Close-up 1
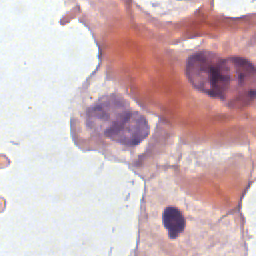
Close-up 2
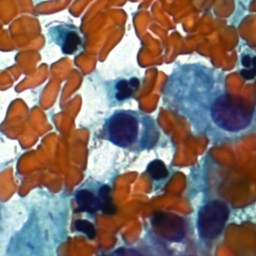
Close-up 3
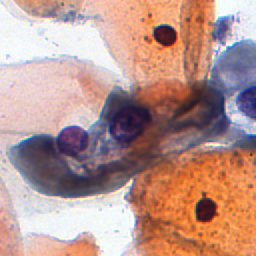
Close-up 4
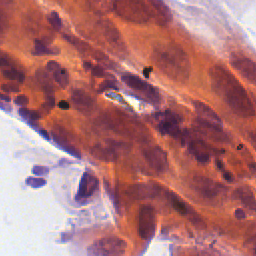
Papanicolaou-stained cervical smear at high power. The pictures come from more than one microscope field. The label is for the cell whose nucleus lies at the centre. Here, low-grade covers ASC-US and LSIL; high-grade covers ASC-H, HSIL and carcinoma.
Close-up 1: low-grade
Close-up 2: negative (NILM)
Close-up 3: low-grade
Close-up 4: low-grade